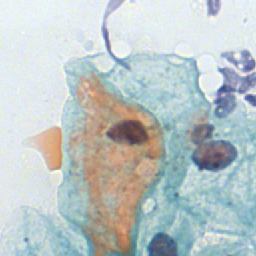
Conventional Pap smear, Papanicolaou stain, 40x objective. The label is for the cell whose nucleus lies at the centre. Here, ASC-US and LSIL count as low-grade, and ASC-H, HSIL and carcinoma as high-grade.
Grade: NILM